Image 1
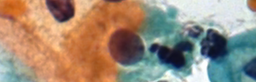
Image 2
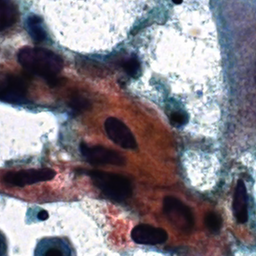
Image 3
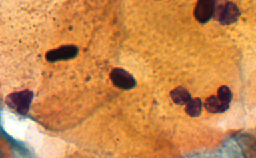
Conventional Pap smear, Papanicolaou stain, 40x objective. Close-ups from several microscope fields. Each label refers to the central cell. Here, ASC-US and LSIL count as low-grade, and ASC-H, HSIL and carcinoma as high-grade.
Image 1: NILM
Image 2: high-grade range, ASC-H to squamous cell carcinoma
Image 3: NILM